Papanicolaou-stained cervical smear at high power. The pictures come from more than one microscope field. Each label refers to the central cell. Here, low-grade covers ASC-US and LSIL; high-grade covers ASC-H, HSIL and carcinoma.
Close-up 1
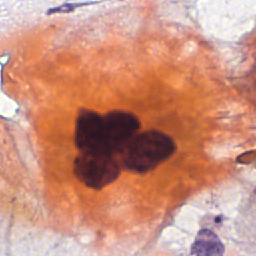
{"grade": "low-grade"}
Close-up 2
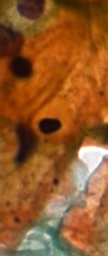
{"grade": "NILM"}
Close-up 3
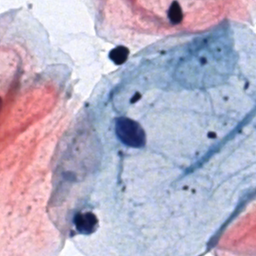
{"grade": "NILM"}
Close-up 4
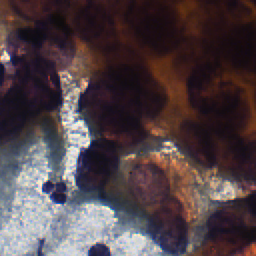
{"grade": "high-grade"}
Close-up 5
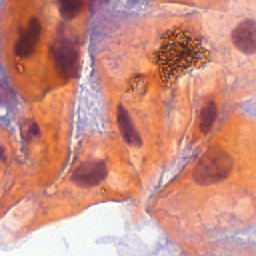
{"grade": "NILM"}